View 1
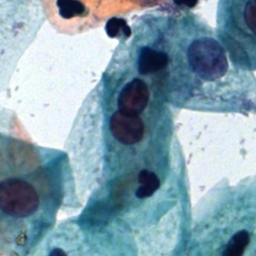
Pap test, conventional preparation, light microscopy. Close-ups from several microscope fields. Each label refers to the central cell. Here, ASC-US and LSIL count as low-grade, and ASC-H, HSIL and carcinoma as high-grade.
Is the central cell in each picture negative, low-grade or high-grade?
Seen here: negative for intraepithelial lesion or malignancy (NILM).
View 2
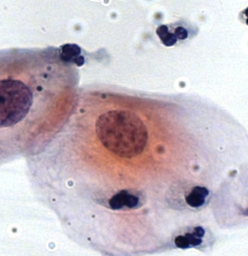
Interpretation: low-grade.
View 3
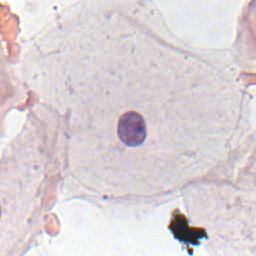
Negative for intraepithelial lesion or malignancy (NILM).